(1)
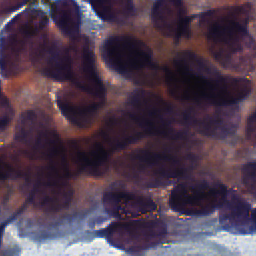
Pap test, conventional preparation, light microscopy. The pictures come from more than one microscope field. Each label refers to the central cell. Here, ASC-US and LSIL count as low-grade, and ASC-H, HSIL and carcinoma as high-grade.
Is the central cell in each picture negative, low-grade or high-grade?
Classified as high-grade squamous abnormality (ASC-H, HSIL or carcinoma).
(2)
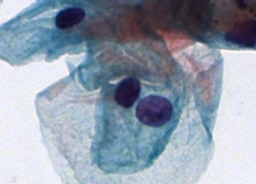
Classified as negative (NILM).
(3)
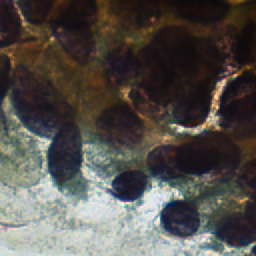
Interpretation: high-grade squamous abnormality (ASC-H, HSIL or carcinoma).
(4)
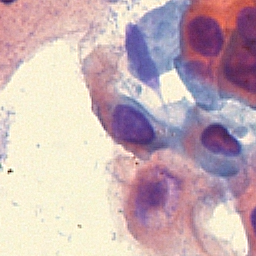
Interpretation: atypical or low-grade squamous change (ASC-US or LSIL).
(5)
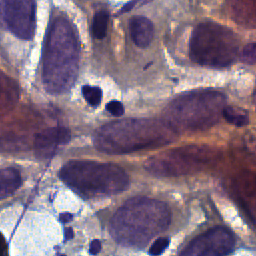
Interpretation: high-grade squamous abnormality (ASC-H, HSIL or carcinoma).
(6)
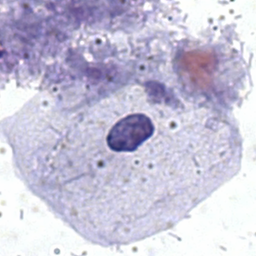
Read as negative (NILM).